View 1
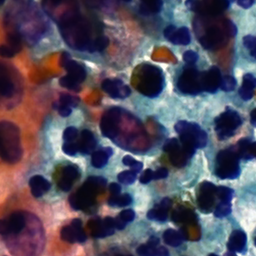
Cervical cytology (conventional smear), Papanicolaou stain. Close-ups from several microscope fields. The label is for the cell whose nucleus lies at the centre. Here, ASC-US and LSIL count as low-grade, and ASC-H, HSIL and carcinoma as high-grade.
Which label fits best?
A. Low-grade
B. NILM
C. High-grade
C. High-grade
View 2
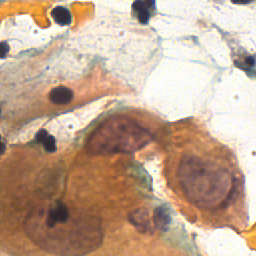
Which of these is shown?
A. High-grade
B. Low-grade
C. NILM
B. Low-grade
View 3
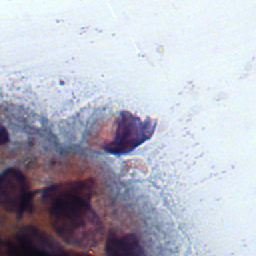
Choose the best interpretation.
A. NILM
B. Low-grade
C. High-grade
C. High-grade